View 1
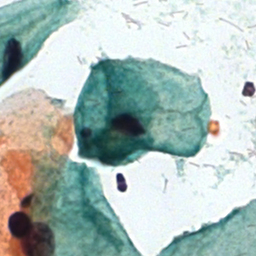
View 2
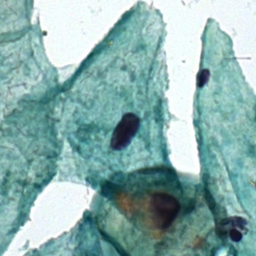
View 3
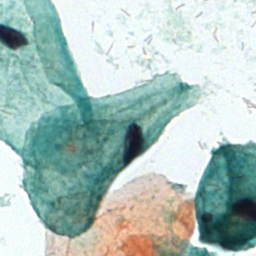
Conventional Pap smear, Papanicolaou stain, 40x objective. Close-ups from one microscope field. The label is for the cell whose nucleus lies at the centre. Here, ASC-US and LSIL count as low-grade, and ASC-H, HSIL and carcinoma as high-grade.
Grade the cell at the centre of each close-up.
View 1: NILM
View 2: NILM
View 3: NILM